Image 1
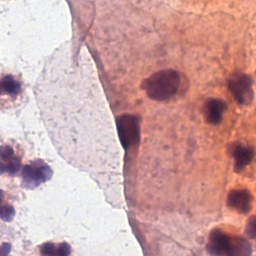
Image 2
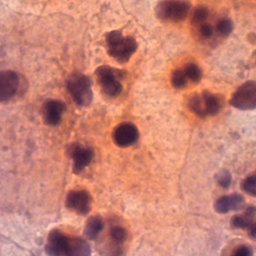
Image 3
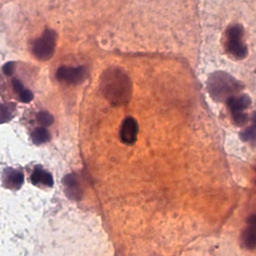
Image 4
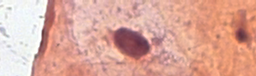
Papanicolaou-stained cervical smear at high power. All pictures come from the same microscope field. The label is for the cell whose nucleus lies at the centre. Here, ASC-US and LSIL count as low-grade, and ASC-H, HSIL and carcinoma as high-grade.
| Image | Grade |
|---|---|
| 1 | NILM |
| 2 | NILM |
| 3 | NILM |
| 4 | NILM |